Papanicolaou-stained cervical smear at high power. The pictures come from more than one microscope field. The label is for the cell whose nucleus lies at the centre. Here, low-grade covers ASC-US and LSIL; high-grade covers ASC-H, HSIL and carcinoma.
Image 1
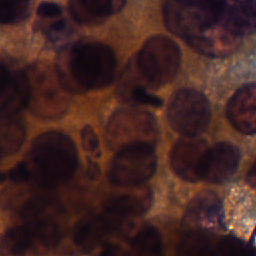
Classified as high-grade.
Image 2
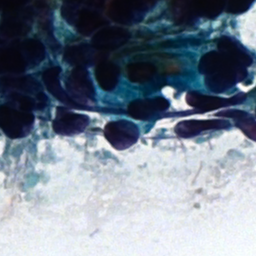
High-grade.